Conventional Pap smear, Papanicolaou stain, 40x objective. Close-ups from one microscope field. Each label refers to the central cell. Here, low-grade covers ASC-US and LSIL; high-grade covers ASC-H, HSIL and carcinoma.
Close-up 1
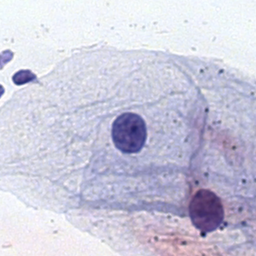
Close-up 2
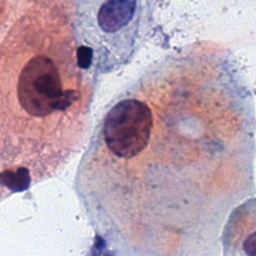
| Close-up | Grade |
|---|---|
| 1 | negative (NILM) |
| 2 | low-grade |